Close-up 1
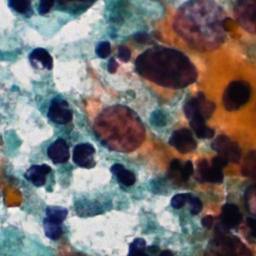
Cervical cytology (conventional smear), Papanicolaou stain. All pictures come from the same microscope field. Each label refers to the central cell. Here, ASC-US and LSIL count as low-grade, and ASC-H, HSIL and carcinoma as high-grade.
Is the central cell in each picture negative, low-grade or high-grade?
Classified as high-grade (ASC-H or worse).
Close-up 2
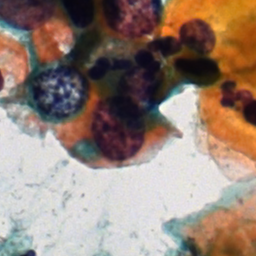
Classified as high-grade (ASC-H or worse).
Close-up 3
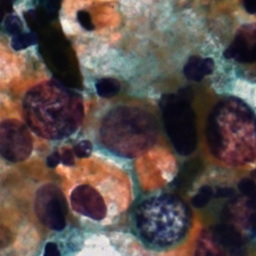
High-grade (ASC-H or worse).
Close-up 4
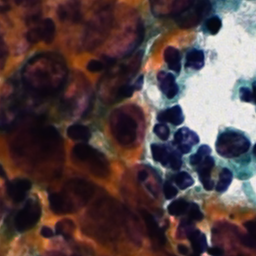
Read as high-grade (ASC-H or worse).
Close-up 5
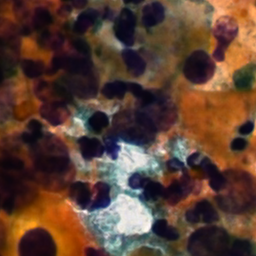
High-grade (ASC-H or worse).
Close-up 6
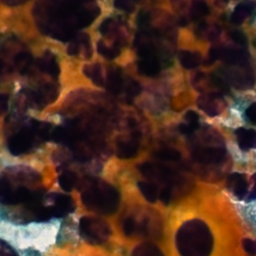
High-grade (ASC-H or worse).
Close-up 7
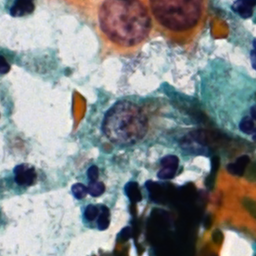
High-grade (ASC-H or worse).
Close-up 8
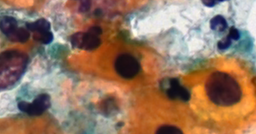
Interpretation: low-grade.